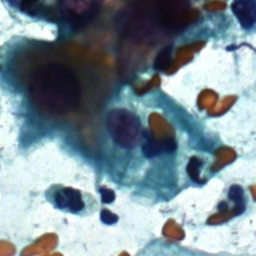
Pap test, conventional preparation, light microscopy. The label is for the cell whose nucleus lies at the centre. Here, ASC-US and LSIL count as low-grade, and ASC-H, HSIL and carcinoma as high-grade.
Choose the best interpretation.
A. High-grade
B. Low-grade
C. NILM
C. NILM